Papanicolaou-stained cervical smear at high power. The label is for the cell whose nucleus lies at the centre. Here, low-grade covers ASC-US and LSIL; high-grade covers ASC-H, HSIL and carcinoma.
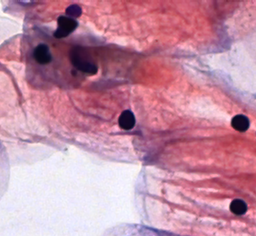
Seen here: negative for intraepithelial lesion or malignancy (NILM).